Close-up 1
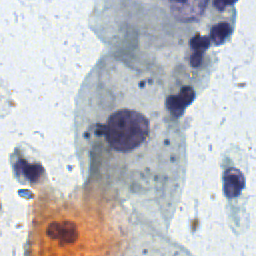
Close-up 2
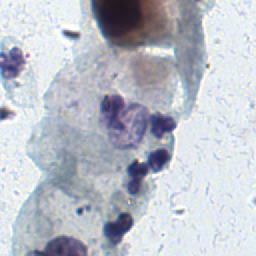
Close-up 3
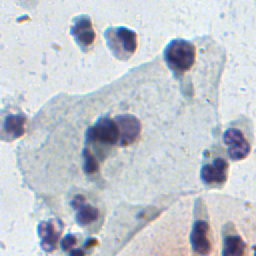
Papanicolaou-stained cervical smear at high power.
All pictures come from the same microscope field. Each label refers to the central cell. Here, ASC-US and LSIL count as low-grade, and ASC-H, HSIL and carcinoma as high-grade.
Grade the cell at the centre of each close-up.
Close-up 1: negative for intraepithelial lesion or malignancy (NILM)
Close-up 2: negative for intraepithelial lesion or malignancy (NILM)
Close-up 3: negative for intraepithelial lesion or malignancy (NILM)